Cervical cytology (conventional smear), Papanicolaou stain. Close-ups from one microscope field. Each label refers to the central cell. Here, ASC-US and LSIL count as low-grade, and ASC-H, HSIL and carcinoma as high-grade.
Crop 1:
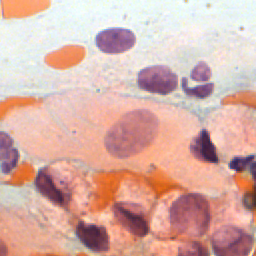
Interpretation: low-grade (ASC-US or LSIL).
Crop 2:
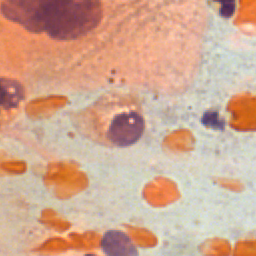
Interpretation: NILM.
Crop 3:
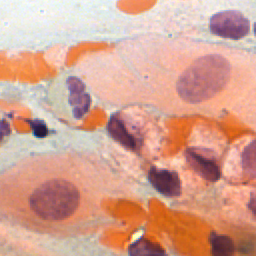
Seen here: NILM.